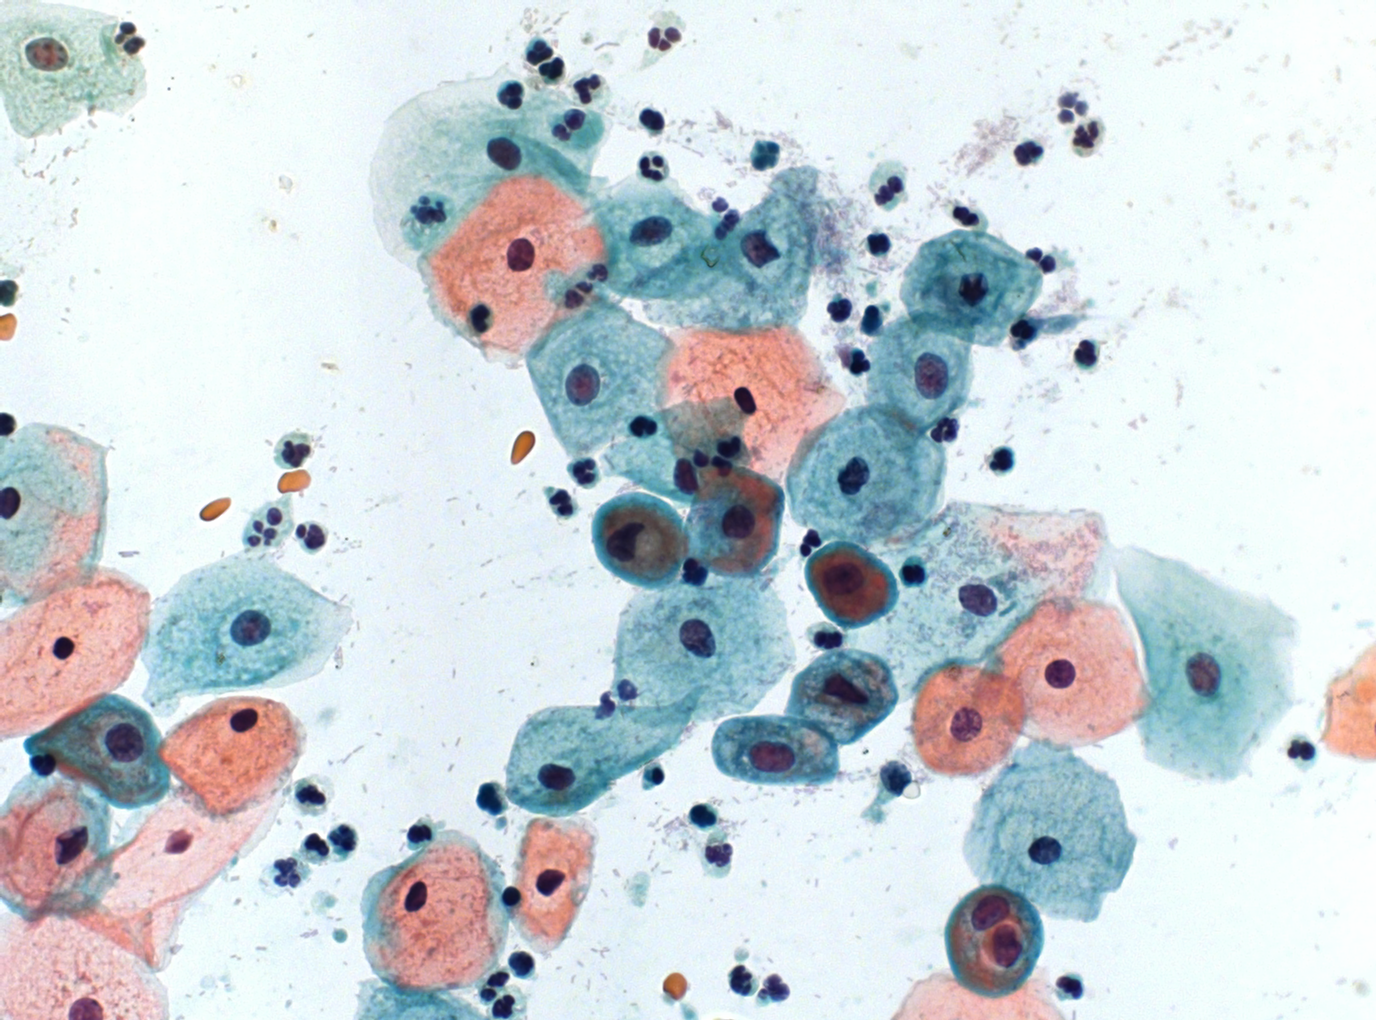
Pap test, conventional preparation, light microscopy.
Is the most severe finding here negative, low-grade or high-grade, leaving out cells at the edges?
Low-grade range, ASC-US to LSIL.
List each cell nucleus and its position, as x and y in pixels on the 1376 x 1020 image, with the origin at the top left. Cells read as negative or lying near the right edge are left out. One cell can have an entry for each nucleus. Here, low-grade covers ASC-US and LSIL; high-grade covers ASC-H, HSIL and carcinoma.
Low-grade at x=624, y=541
Low-grade at x=849, y=580
Low-grade at x=848, y=690
Low-grade at x=990, y=904
Low-grade at x=1007, y=941